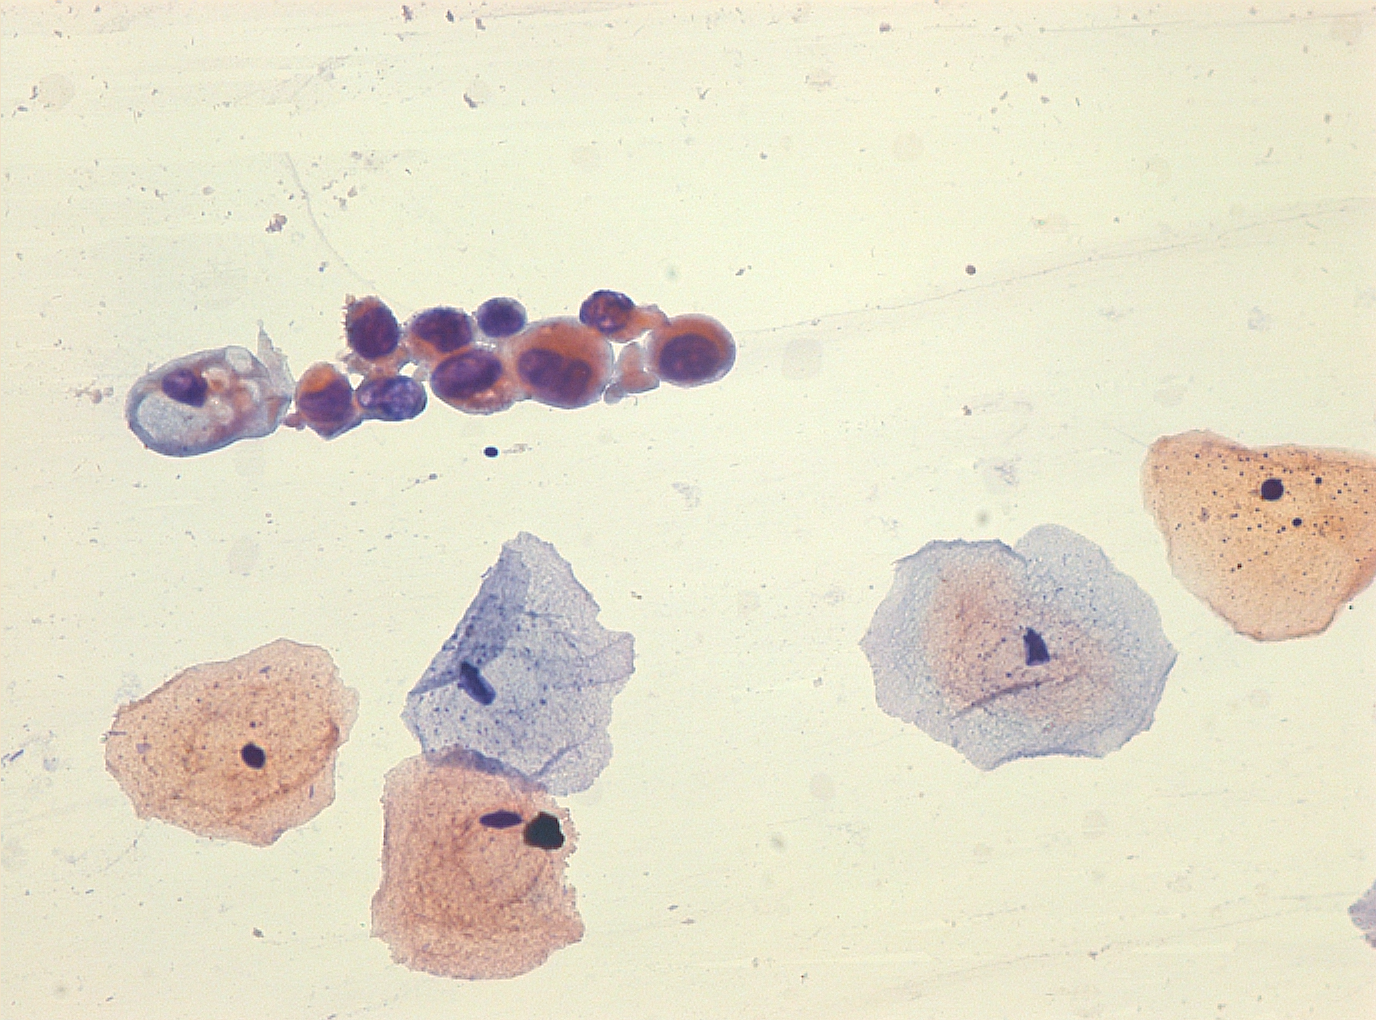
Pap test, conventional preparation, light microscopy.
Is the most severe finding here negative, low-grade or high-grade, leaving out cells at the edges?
High-grade (ASC-H or worse).
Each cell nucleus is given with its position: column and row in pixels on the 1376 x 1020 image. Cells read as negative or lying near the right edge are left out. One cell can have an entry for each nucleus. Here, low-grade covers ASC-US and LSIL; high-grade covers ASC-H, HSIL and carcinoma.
High-grade at column 602, row 307
High-grade at column 504, row 313
High-grade at column 447, row 324
High-grade at column 369, row 333
High-grade at column 694, row 355
High-grade at column 540, row 361
High-grade at column 468, row 368
High-grade at column 575, row 380
Low-grade at column 186, row 386
High-grade at column 326, row 399
High-grade at column 391, row 399